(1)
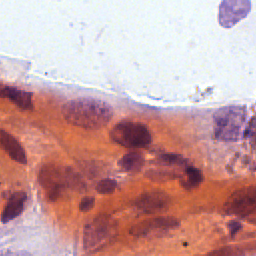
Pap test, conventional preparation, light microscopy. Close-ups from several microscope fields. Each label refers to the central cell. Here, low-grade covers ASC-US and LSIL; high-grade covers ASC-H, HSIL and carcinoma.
Grade: low-grade range, ASC-US to LSIL
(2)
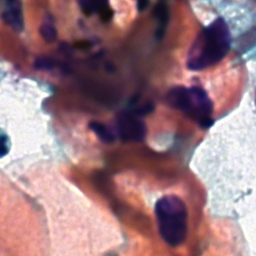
Grade: low-grade range, ASC-US to LSIL
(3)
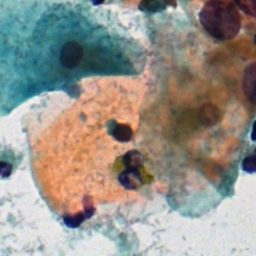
Grade: NILM
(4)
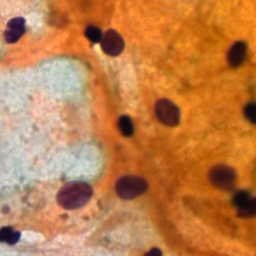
Grade: NILM
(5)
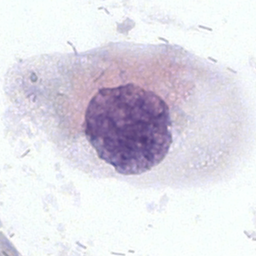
Grade: low-grade range, ASC-US to LSIL
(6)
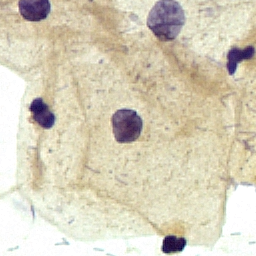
Grade: NILM